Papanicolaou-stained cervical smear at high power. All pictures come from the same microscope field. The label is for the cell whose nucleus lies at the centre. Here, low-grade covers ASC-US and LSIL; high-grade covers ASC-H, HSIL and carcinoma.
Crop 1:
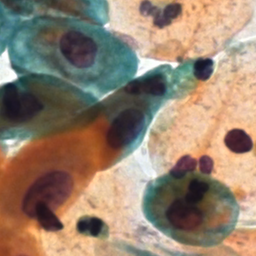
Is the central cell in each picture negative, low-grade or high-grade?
Negative for intraepithelial lesion or malignancy (NILM).
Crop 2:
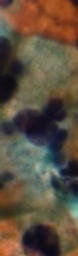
Negative for intraepithelial lesion or malignancy (NILM).
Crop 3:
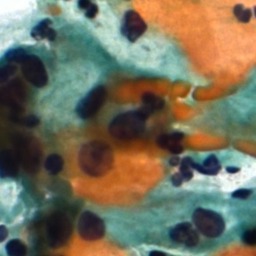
Interpretation: negative for intraepithelial lesion or malignancy (NILM).
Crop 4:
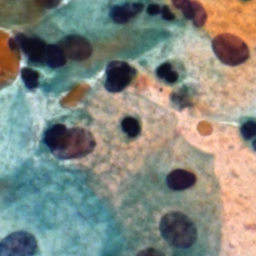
Interpretation: negative for intraepithelial lesion or malignancy (NILM).